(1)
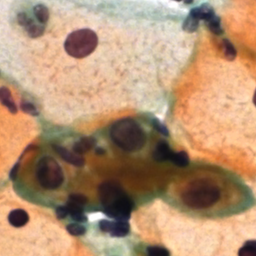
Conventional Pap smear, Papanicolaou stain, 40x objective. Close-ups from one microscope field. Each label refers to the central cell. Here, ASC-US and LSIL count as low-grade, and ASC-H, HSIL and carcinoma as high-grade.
Grade: negative for intraepithelial lesion or malignancy (NILM)
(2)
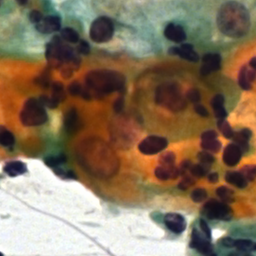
Grade: negative for intraepithelial lesion or malignancy (NILM)